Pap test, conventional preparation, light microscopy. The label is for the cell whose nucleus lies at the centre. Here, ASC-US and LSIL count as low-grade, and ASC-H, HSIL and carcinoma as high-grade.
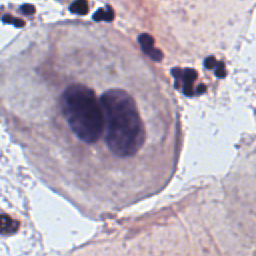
Low-grade.